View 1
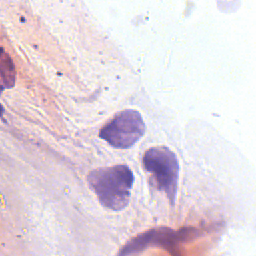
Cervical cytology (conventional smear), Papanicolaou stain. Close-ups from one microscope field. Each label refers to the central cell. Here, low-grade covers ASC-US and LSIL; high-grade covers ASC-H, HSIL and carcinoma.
Read as low-grade (ASC-US or LSIL).
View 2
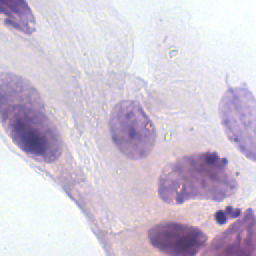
Classified as low-grade (ASC-US or LSIL).
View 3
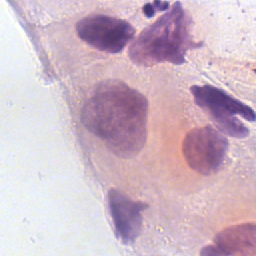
Seen here: low-grade (ASC-US or LSIL).
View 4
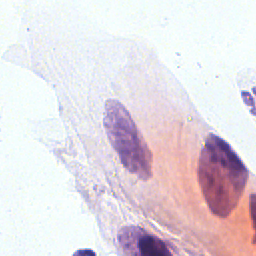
Read as low-grade (ASC-US or LSIL).